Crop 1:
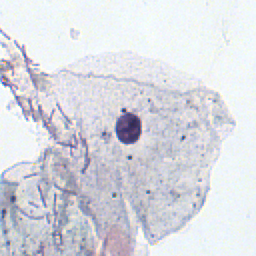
Conventional Pap smear, Papanicolaou stain, 40x objective.
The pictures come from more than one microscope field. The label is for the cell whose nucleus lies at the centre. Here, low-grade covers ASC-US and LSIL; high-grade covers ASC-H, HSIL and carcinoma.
Read as negative (NILM).
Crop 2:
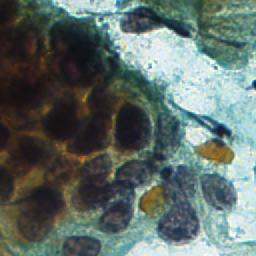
Classified as high-grade range, ASC-H to squamous cell carcinoma.
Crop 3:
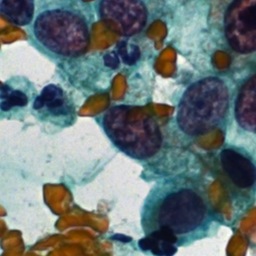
Classified as high-grade range, ASC-H to squamous cell carcinoma.
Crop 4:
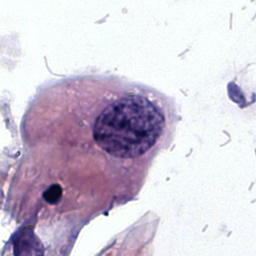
Read as low-grade.
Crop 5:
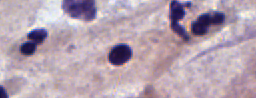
Negative (NILM).